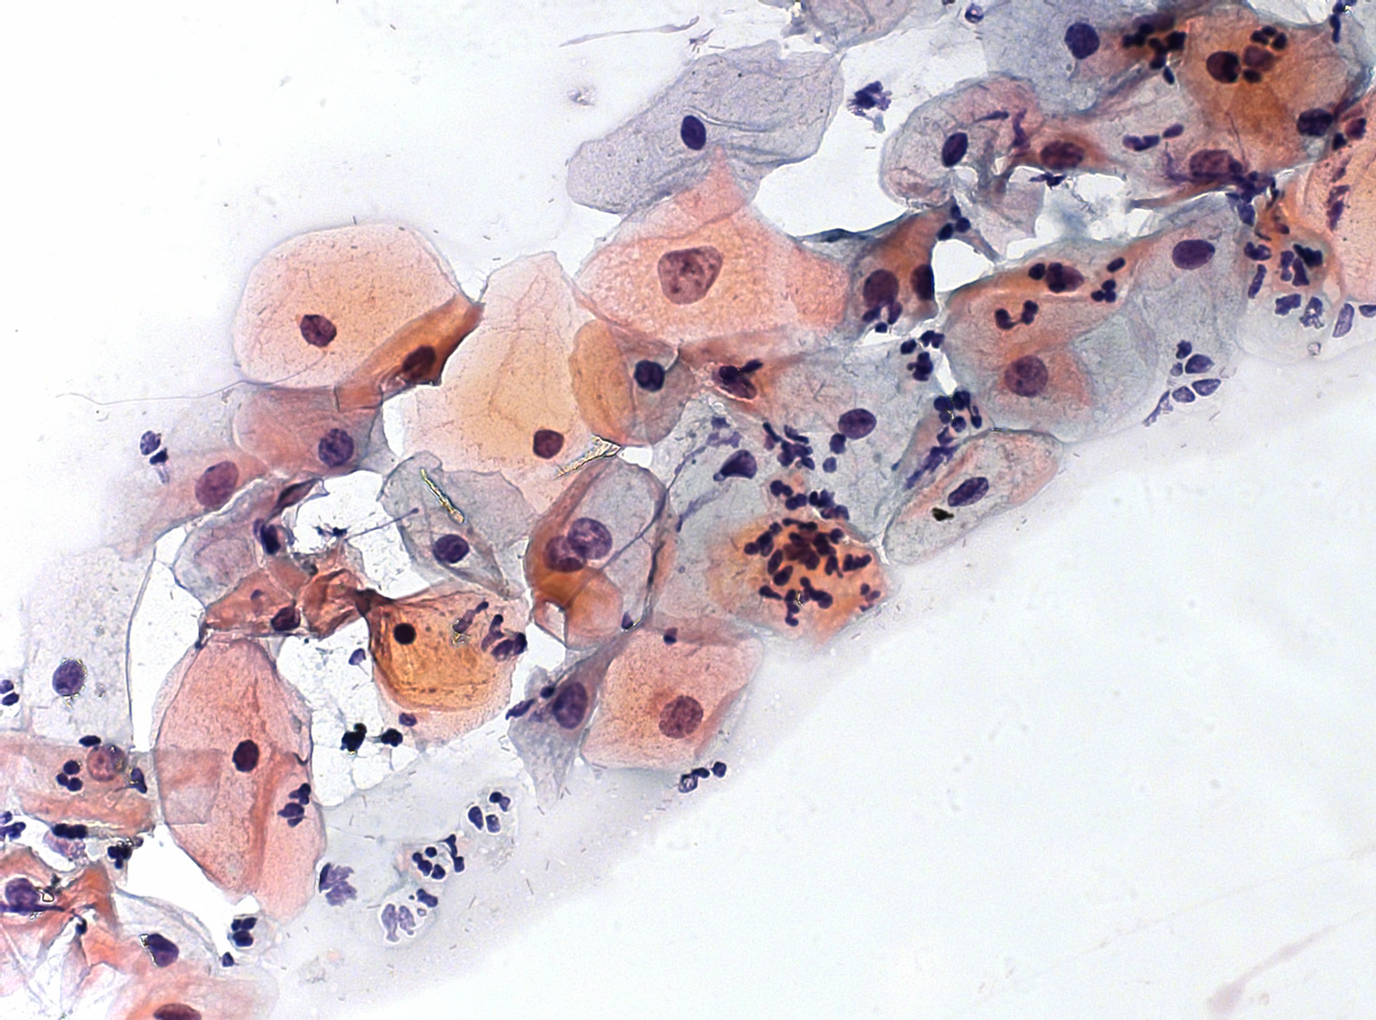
Conventional Pap smear, Papanicolaou stain, 40x objective.
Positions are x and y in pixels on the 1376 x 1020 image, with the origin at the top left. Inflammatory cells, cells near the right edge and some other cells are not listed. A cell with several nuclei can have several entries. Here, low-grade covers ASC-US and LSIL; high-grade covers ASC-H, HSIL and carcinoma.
NILM at x=1085, y=37
NILM at x=1219, y=62
NILM at x=690, y=132
NILM at x=954, y=153
NILM at x=1074, y=155
NILM at x=1210, y=169
NILM at x=1203, y=240
NILM at x=919, y=275
Low-grade at x=689, y=277
NILM at x=1074, y=280
NILM at x=884, y=292
NILM at x=327, y=344
NILM at x=417, y=356
NILM at x=635, y=374
NILM at x=1029, y=379
NILM at x=745, y=389
NILM at x=874, y=414
NILM at x=545, y=430
NILM at x=348, y=450
NILM at x=743, y=456
NILM at x=215, y=489
NILM at x=984, y=490
Low-grade at x=593, y=534
Low-grade at x=569, y=546
NILM at x=449, y=548
NILM at x=265, y=618
NILM at x=403, y=628
NILM at x=70, y=675
NILM at x=567, y=703
NILM at x=675, y=712
NILM at x=247, y=753
NILM at x=102, y=755
NILM at x=33, y=893
NILM at x=163, y=949
NILM at x=180, y=1013
Most severe finding listed: atypical or low-grade squamous change (ASC-US or LSIL).